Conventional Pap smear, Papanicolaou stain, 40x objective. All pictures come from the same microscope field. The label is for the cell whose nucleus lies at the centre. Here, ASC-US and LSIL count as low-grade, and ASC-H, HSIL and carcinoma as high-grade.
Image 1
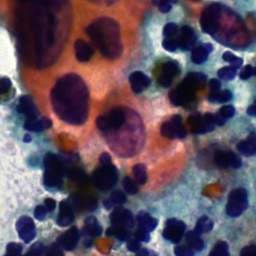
{"grade": "high-grade"}
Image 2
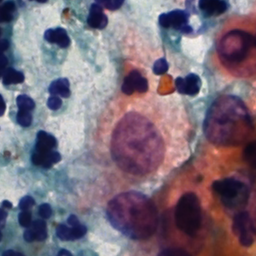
{"grade": "high-grade"}
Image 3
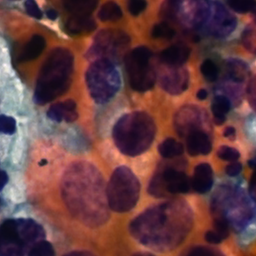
{"grade": "high-grade"}
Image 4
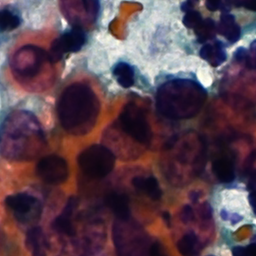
{"grade": "high-grade"}
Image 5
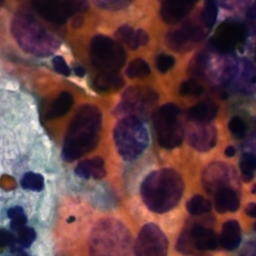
{"grade": "high-grade"}